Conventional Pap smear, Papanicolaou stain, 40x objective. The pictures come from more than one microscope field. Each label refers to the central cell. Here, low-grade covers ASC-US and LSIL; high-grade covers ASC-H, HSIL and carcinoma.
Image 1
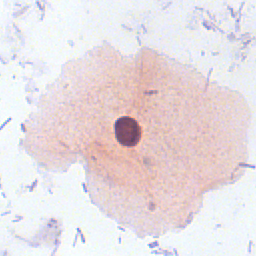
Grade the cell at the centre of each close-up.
Interpretation: NILM.
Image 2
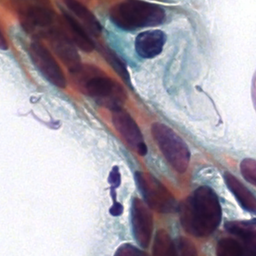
Classified as high-grade.
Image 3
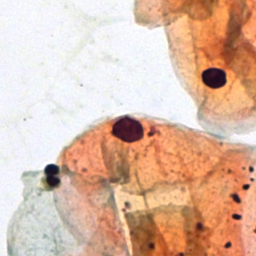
Classified as NILM.